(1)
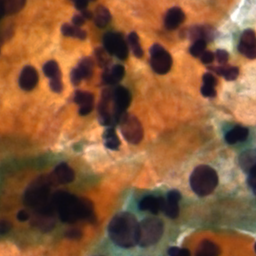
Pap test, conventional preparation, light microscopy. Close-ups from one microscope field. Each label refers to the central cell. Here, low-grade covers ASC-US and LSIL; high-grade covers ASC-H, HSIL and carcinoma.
Read as negative for intraepithelial lesion or malignancy (NILM).
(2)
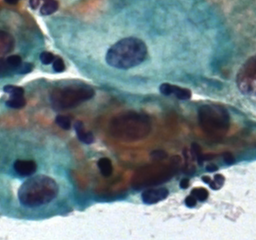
Classified as negative for intraepithelial lesion or malignancy (NILM).
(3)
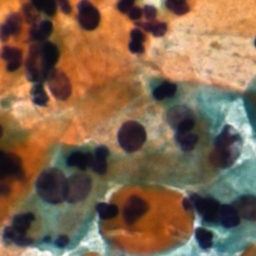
Seen here: negative for intraepithelial lesion or malignancy (NILM).
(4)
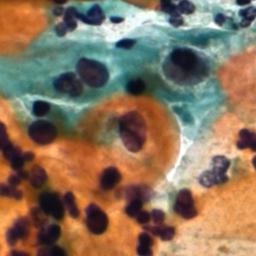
Read as negative for intraepithelial lesion or malignancy (NILM).